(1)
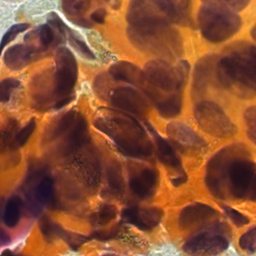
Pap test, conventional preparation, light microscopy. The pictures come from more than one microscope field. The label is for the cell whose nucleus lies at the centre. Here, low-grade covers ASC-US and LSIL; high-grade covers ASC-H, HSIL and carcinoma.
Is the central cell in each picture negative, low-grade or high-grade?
Seen here: high-grade range, ASC-H to squamous cell carcinoma.
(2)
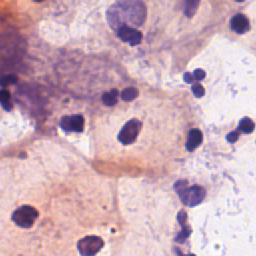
Read as NILM.
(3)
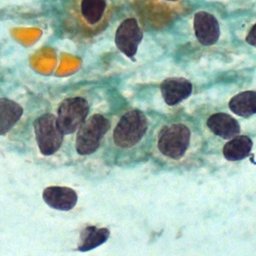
Seen here: NILM.